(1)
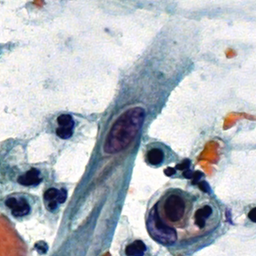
Pap test, conventional preparation, light microscopy.
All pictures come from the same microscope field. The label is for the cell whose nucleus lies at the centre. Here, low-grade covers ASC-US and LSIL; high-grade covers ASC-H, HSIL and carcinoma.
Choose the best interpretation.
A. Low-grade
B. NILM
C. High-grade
A. Low-grade
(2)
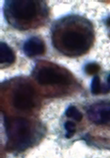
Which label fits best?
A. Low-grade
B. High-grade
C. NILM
B. High-grade
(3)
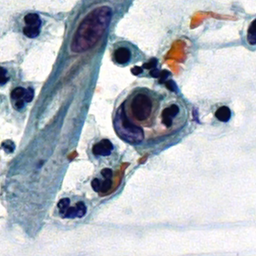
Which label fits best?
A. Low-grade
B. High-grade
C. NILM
B. High-grade